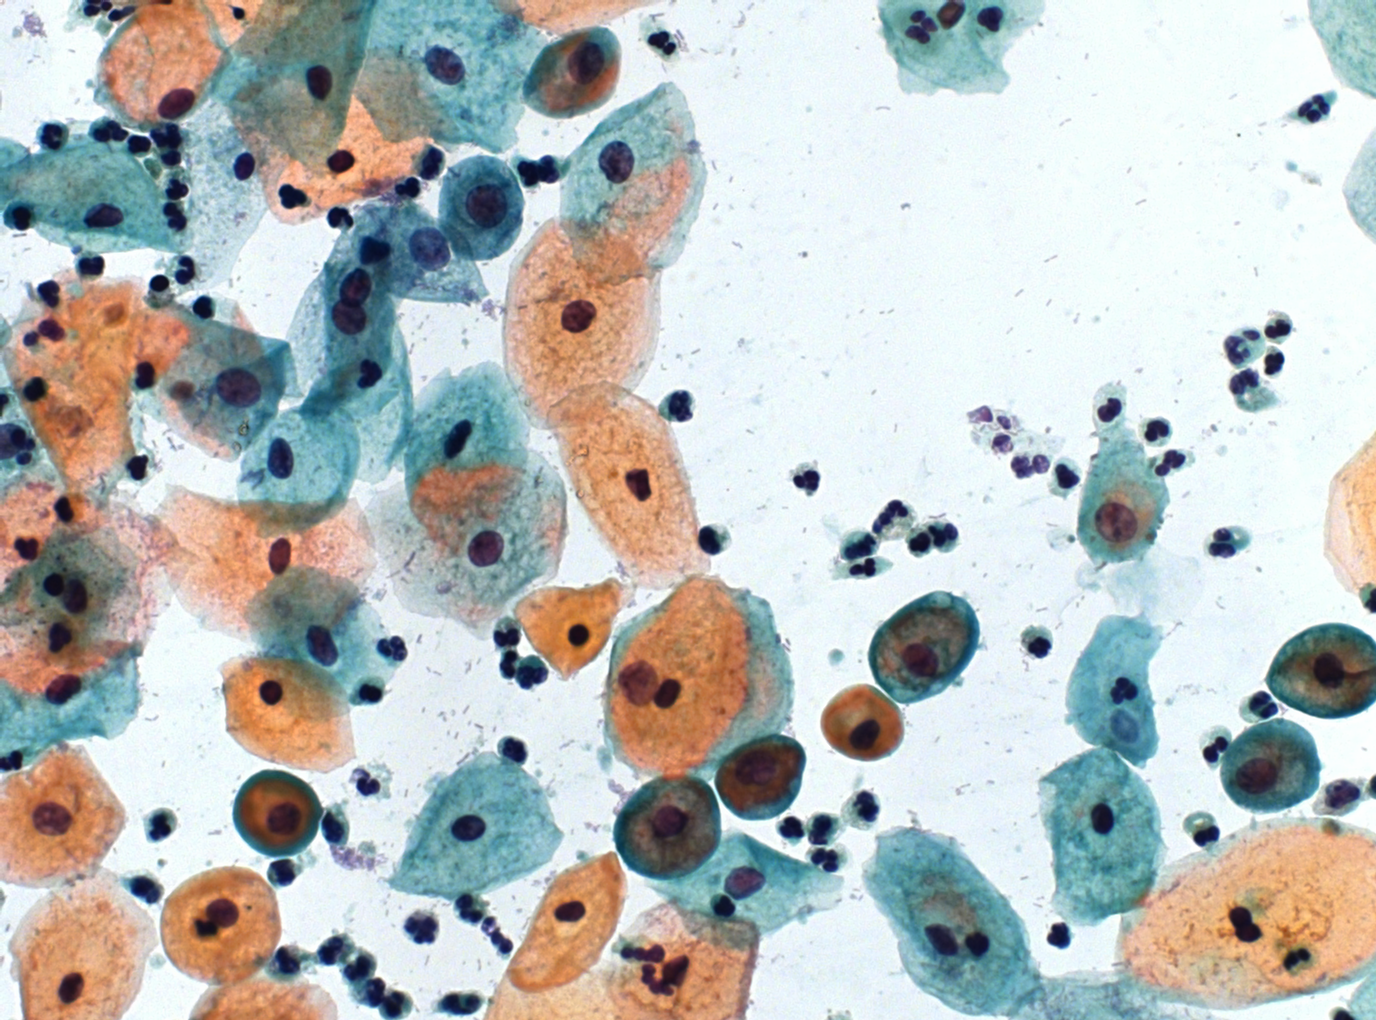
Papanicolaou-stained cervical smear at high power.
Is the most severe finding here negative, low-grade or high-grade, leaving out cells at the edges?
Negative (NILM).
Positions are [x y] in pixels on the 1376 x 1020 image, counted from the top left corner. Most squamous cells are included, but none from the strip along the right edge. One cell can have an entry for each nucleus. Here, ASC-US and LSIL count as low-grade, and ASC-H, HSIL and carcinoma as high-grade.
1. NILM: [952 11]
2. NILM: [587 61]
3. NILM: [442 62]
4. NILM: [320 78]
5. NILM: [178 100]
6. NILM: [246 160]
7. NILM: [336 164]
8. NILM: [612 166]
9. NILM: [487 204]
10. NILM: [104 214]
11. NILM: [430 248]
12. NILM: [356 288]
13. NILM: [350 318]
14. NILM: [578 318]
15. NILM: [232 388]
16. NILM: [454 434]
17. NILM: [280 454]
18. NILM: [638 486]
19. NILM: [1110 526]
20. NILM: [484 546]
21. NILM: [278 558]
22. NILM: [68 598]
23. NILM: [576 638]
24. NILM: [322 644]
25. NILM: [922 662]
26. NILM: [66 682]
27. NILM: [670 690]
28. NILM: [260 692]
29. NILM: [866 734]
30. NILM: [756 763]
31. NILM: [1259 776]
32. NILM: [282 816]
33. NILM: [56 818]
34. NILM: [1100 818]
35. NILM: [671 822]
36. NILM: [470 830]
37. NILM: [740 882]
38. NILM: [568 908]
39. NILM: [222 911]
40. NILM: [1242 916]
41. NILM: [1250 932]
42. NILM: [946 937]
43. NILM: [981 941]
44. NILM: [678 971]
45. NILM: [71 985]